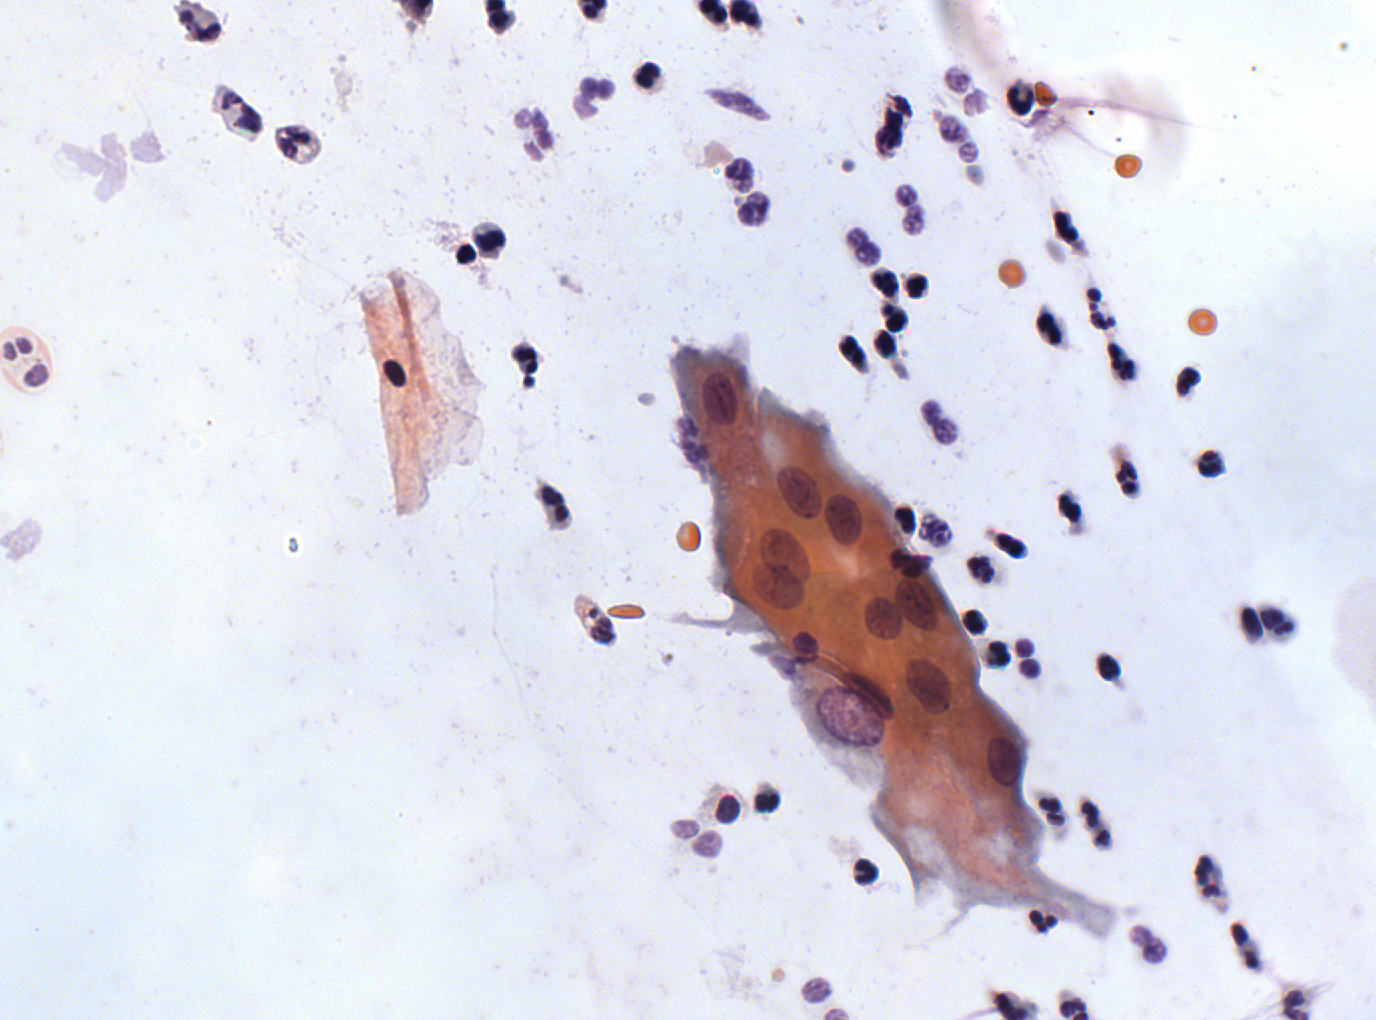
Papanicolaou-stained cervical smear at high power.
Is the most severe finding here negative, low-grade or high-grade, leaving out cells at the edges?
Atypical or low-grade squamous change (ASC-US or LSIL).
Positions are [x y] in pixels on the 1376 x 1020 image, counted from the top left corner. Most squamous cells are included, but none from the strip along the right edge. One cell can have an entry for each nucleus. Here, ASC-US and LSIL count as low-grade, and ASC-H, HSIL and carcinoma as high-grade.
- [397 371]: NILM
- [724 404]: low-grade
- [804 475]: low-grade
- [855 514]: low-grade
- [788 542]: low-grade
- [783 587]: low-grade
- [920 596]: low-grade
- [890 612]: low-grade
- [943 681]: low-grade
- [862 715]: low-grade
- [1000 746]: low-grade